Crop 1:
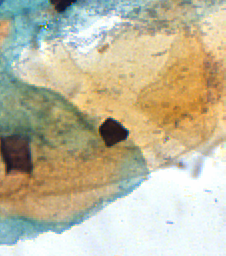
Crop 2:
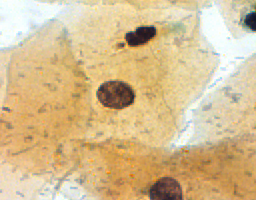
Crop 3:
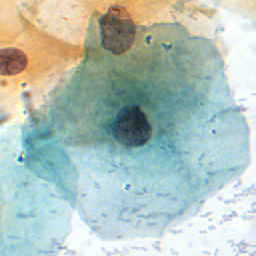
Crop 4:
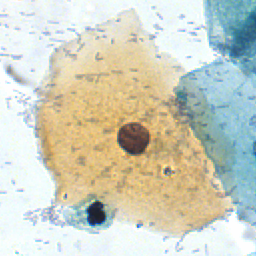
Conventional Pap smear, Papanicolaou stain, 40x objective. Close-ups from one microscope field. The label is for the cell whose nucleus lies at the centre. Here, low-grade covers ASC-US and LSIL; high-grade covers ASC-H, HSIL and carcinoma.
Crop 1: negative for intraepithelial lesion or malignancy (NILM)
Crop 2: negative for intraepithelial lesion or malignancy (NILM)
Crop 3: negative for intraepithelial lesion or malignancy (NILM)
Crop 4: negative for intraepithelial lesion or malignancy (NILM)